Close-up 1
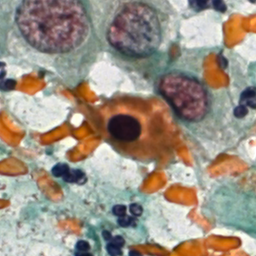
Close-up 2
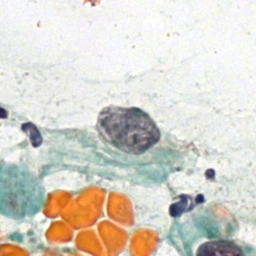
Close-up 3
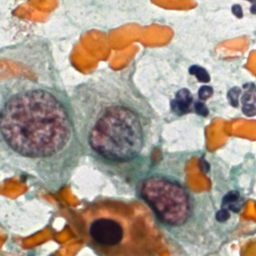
Cervical cytology (conventional smear), Papanicolaou stain.
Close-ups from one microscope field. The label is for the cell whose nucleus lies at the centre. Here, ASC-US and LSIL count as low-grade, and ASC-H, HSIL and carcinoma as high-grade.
Close-up 1: negative for intraepithelial lesion or malignancy (NILM)
Close-up 2: high-grade
Close-up 3: high-grade